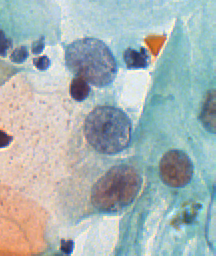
Cervical cytology (conventional smear), Papanicolaou stain.
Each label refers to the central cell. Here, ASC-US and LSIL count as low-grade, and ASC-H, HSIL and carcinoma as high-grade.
Read as low-grade.